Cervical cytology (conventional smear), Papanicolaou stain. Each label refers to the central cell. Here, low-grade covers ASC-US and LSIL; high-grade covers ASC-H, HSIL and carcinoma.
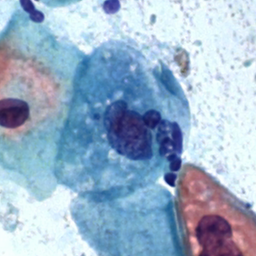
{"grade": "low-grade"}